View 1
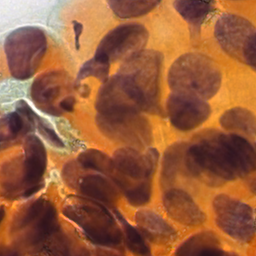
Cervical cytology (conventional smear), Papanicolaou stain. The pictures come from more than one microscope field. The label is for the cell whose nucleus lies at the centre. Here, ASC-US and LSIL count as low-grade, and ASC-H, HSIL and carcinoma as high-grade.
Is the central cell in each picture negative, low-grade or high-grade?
High-grade (ASC-H or worse).
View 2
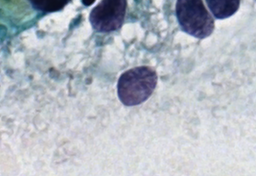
Seen here: high-grade (ASC-H or worse).
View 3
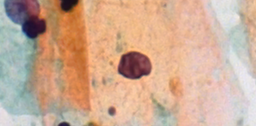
Read as negative (NILM).
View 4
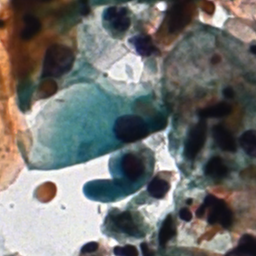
Read as negative (NILM).
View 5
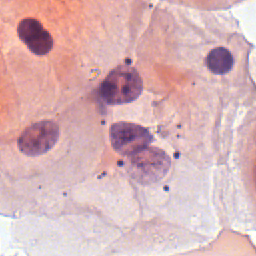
Classified as low-grade.